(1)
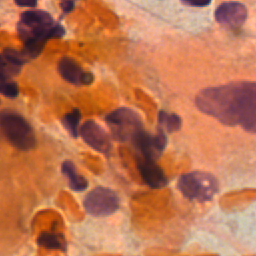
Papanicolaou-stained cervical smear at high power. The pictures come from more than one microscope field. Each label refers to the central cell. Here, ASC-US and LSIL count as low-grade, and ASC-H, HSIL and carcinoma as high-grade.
Classified as NILM.
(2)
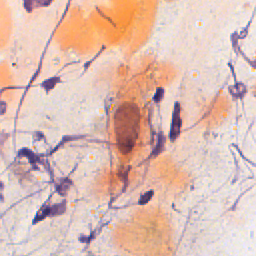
Interpretation: NILM.
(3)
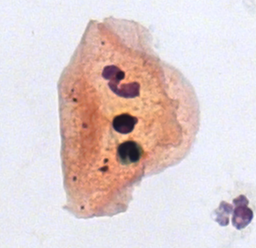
Read as NILM.
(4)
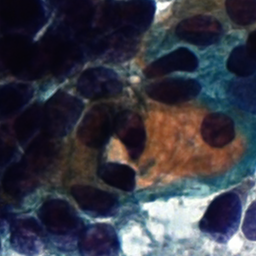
Interpretation: high-grade.